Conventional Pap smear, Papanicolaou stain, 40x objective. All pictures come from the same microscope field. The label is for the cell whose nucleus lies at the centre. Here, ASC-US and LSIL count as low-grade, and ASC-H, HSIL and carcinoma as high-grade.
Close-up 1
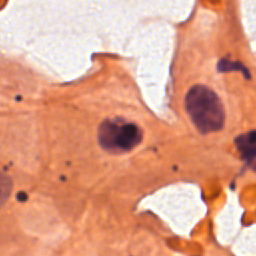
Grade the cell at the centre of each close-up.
Seen here: low-grade.
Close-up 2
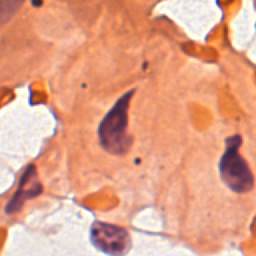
Seen here: low-grade.
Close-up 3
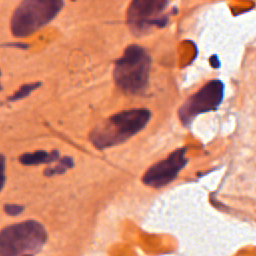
Interpretation: low-grade.
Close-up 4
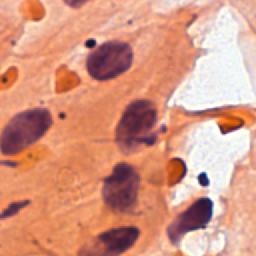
Seen here: low-grade.